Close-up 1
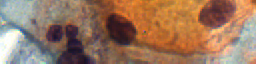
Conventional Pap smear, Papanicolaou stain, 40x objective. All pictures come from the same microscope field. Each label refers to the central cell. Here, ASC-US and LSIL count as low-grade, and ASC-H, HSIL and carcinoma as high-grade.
{"grade": "NILM"}
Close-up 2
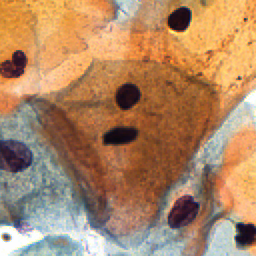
{"grade": "NILM"}
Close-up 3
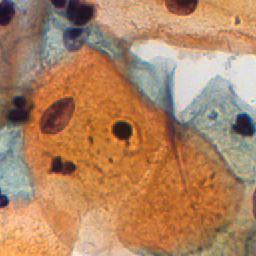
{"grade": "NILM"}
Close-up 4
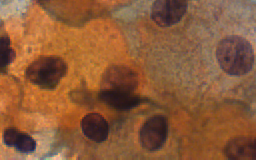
{"grade": "NILM"}
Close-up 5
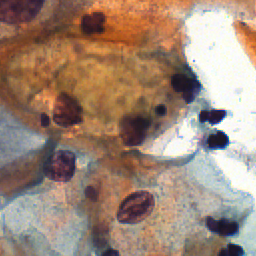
{"grade": "NILM"}